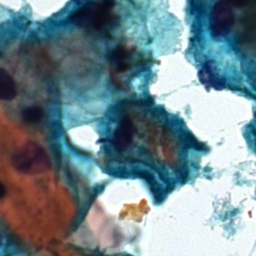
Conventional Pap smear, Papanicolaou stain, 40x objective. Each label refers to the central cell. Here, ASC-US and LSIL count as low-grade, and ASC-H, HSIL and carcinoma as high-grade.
Grade: negative (NILM)